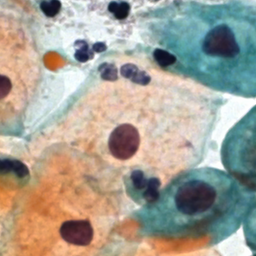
Pap test, conventional preparation, light microscopy.
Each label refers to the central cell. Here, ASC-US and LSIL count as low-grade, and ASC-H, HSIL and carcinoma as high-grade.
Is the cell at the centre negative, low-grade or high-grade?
Classified as NILM.